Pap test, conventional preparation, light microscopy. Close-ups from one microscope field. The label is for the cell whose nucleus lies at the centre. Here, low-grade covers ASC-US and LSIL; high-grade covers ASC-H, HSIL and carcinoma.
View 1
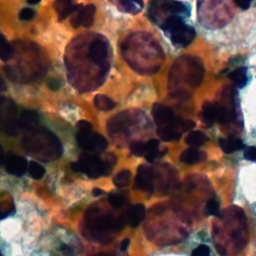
Classified as high-grade range, ASC-H to squamous cell carcinoma.
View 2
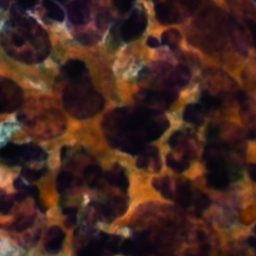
Read as high-grade range, ASC-H to squamous cell carcinoma.
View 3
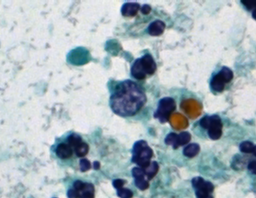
Seen here: high-grade range, ASC-H to squamous cell carcinoma.
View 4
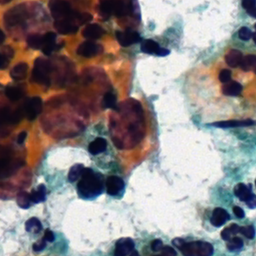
High-grade range, ASC-H to squamous cell carcinoma.
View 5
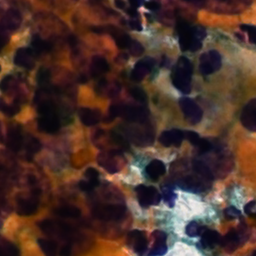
Classified as high-grade range, ASC-H to squamous cell carcinoma.